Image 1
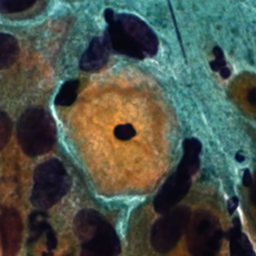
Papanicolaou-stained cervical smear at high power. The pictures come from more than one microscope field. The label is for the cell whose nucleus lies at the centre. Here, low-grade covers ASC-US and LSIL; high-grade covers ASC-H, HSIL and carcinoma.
{"grade": "NILM"}
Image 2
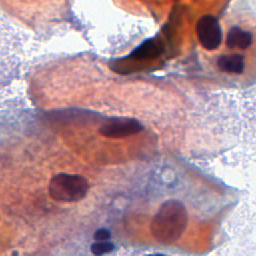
{"grade": "NILM"}
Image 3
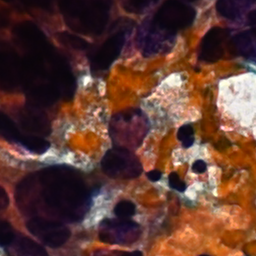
{"grade": "high-grade"}